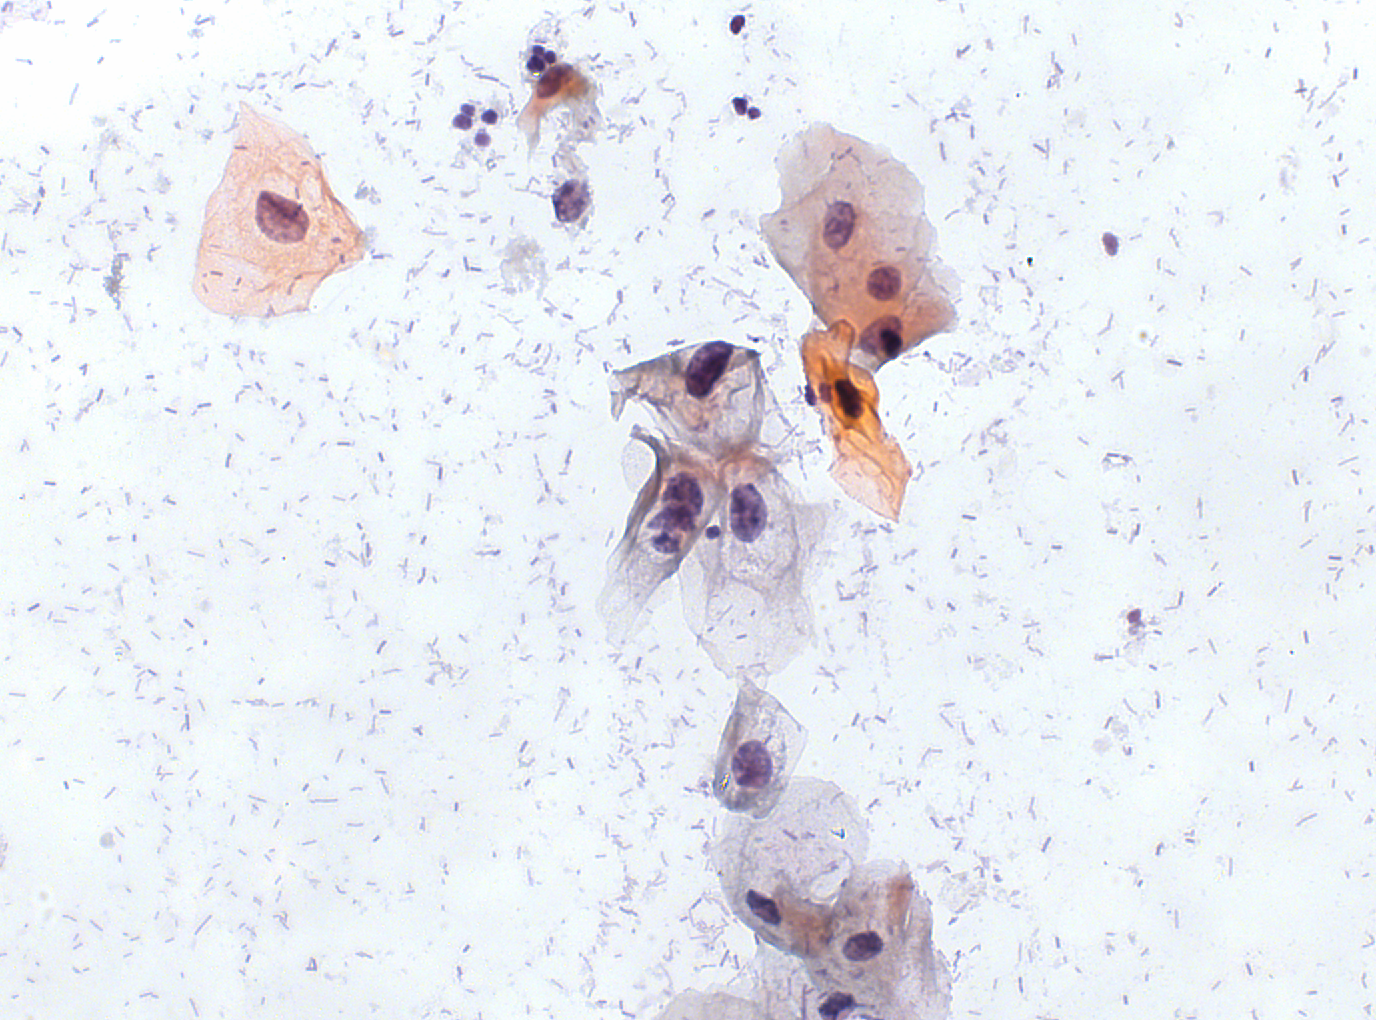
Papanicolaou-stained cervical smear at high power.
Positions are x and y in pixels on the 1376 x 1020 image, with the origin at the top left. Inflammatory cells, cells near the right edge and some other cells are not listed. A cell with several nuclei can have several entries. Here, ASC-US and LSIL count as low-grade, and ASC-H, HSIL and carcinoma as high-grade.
1. NILM: x=559, y=75
2. Low-grade: x=283, y=216
3. NILM: x=843, y=225
4. NILM: x=883, y=270
5. NILM: x=885, y=324
6. Low-grade: x=710, y=359
7. Low-grade: x=847, y=395
8. Low-grade: x=687, y=489
9. Low-grade: x=757, y=507
10. Low-grade: x=674, y=516
11. Low-grade: x=753, y=759
12. NILM: x=764, y=911
13. NILM: x=862, y=952
14. NILM: x=848, y=999
Listed nuclei by grade: 7 NILM and 7 low-grade.
Highest grade among these cells: low-grade range, ASC-US to LSIL.